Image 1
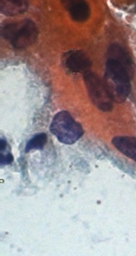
Cervical cytology (conventional smear), Papanicolaou stain.
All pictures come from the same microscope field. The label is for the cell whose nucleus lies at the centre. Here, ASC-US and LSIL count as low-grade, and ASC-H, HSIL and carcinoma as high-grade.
Grade: high-grade squamous abnormality (ASC-H, HSIL or carcinoma)
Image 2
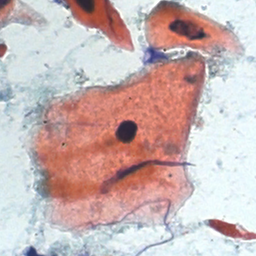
Grade: negative for intraepithelial lesion or malignancy (NILM)